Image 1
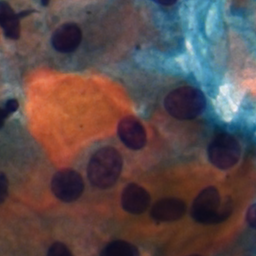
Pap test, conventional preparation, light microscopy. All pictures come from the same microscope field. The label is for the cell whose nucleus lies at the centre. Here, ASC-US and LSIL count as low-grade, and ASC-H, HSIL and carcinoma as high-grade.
{"grade": "NILM"}
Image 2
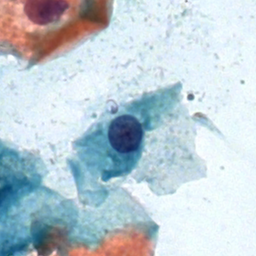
{"grade": "NILM"}
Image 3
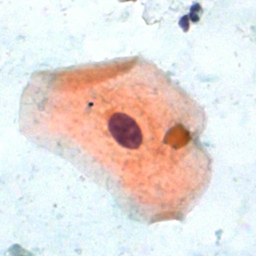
{"grade": "NILM"}